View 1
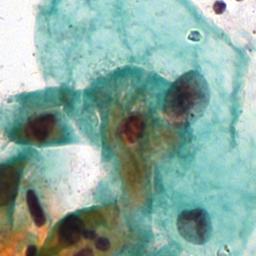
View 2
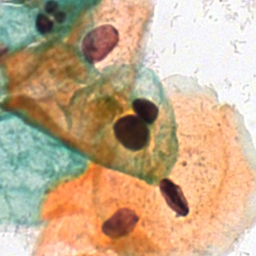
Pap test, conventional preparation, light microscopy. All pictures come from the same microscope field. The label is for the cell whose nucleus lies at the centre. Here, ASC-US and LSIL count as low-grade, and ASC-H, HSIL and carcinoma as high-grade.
View 1: NILM
View 2: NILM